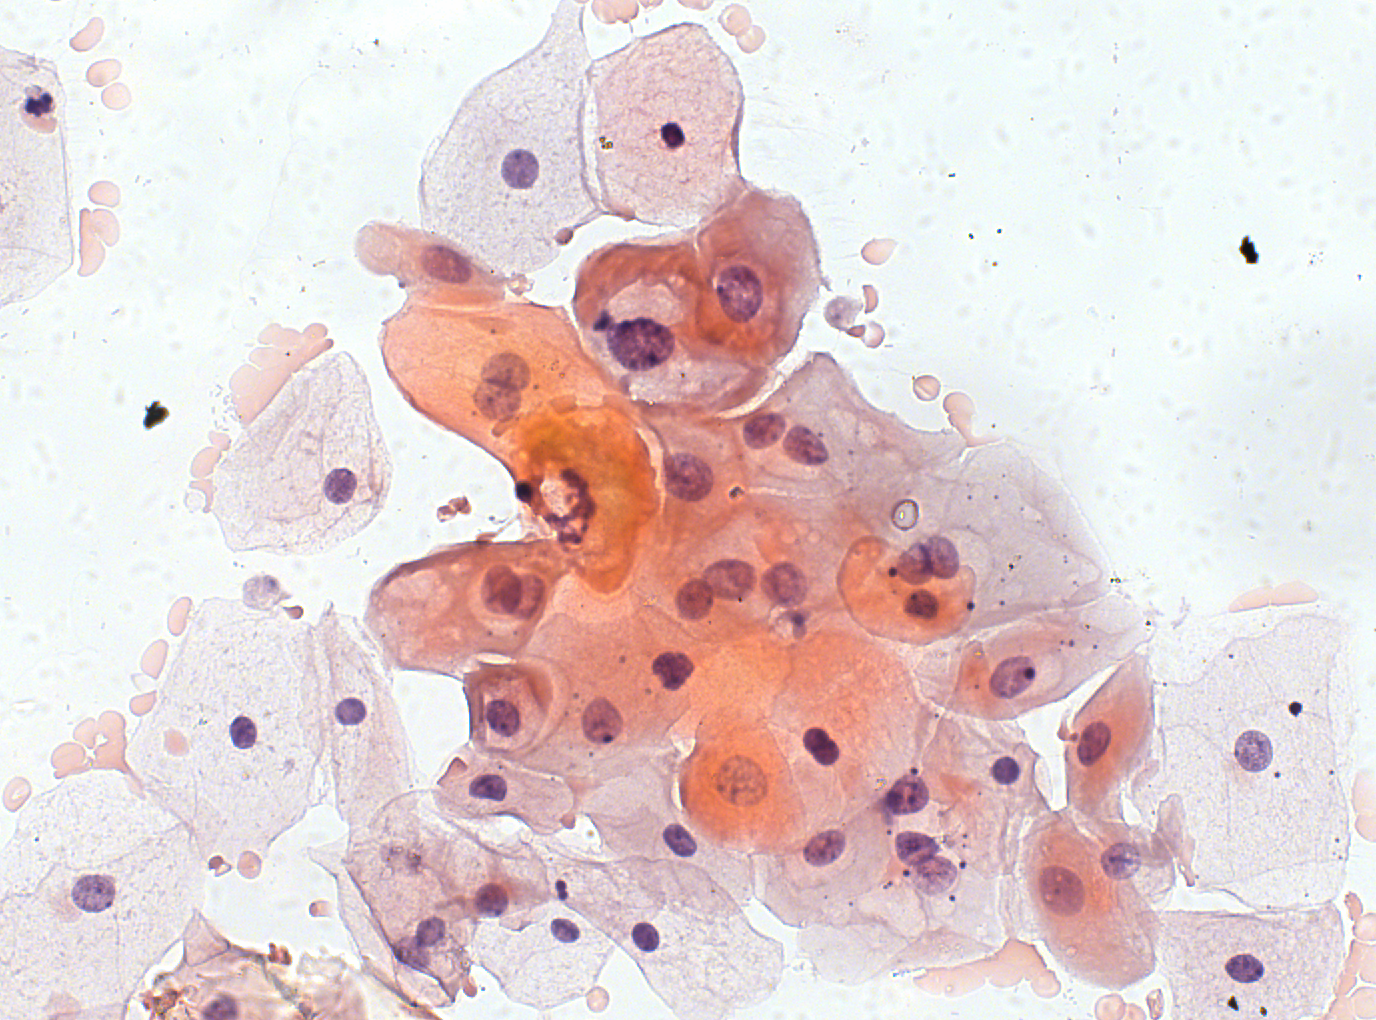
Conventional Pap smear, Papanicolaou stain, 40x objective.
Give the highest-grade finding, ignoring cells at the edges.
Low-grade (ASC-US or LSIL).
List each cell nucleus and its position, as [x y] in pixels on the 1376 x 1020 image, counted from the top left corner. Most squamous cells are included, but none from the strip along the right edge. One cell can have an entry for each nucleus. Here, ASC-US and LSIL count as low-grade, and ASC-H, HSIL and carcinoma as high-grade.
1. NILM: [674 131]
2. NILM: [524 172]
3. NILM: [449 264]
4. Low-grade: [743 291]
5. Low-grade: [639 346]
6. Low-grade: [506 365]
7. Low-grade: [498 404]
8. Low-grade: [770 428]
9. Low-grade: [800 441]
10. Low-grade: [690 465]
11. NILM: [341 485]
12. Low-grade: [938 558]
13. Low-grade: [912 562]
14. Low-grade: [734 573]
15. Low-grade: [787 581]
16. Low-grade: [517 590]
17. Low-grade: [698 597]
18. Low-grade: [531 599]
19. NILM: [680 661]
20. Low-grade: [1018 672]
21. NILM: [338 716]
22. Low-grade: [502 720]
23. NILM: [588 722]
24. NILM: [243 729]
25. NILM: [1092 743]
26. NILM: [817 752]
27. NILM: [1260 759]
28. Low-grade: [743 780]
29. NILM: [500 786]
30. Low-grade: [907 795]
31. NILM: [684 835]
32. Low-grade: [914 838]
33. NILM: [1128 858]
34. Low-grade: [934 871]
35. Low-grade: [946 875]
36. Low-grade: [1064 888]
37. NILM: [96 890]
38. NILM: [492 895]
39. NILM: [431 919]
40. NILM: [561 927]
41. NILM: [634 937]
42. NILM: [421 940]
43. NILM: [1248 961]